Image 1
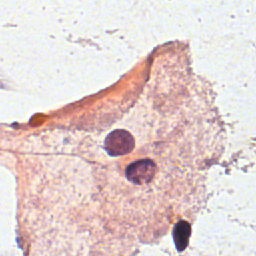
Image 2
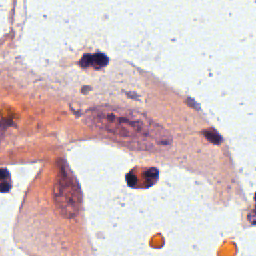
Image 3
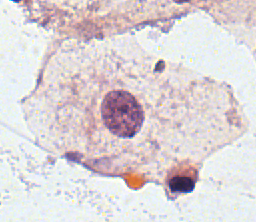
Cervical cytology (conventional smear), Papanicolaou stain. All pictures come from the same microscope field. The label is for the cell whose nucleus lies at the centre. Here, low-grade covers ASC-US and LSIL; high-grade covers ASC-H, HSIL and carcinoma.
Image 1: NILM
Image 2: low-grade (ASC-US or LSIL)
Image 3: NILM